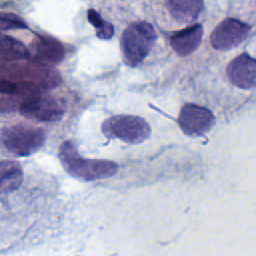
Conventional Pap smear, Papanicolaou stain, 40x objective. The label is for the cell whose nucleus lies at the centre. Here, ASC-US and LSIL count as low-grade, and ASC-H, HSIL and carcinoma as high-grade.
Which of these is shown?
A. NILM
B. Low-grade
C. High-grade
A. NILM